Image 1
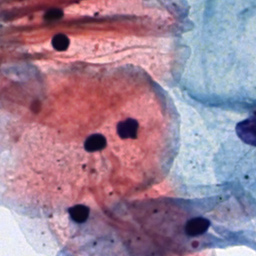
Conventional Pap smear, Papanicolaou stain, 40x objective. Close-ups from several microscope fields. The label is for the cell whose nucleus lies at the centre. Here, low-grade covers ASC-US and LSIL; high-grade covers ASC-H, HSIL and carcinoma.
Seen here: negative (NILM).
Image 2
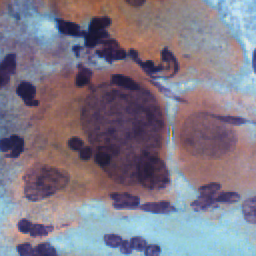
Low-grade.
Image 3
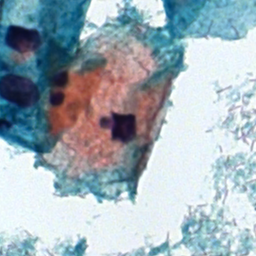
Read as negative (NILM).
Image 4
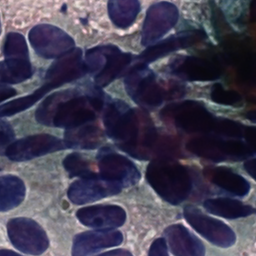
Read as high-grade squamous abnormality (ASC-H, HSIL or carcinoma).
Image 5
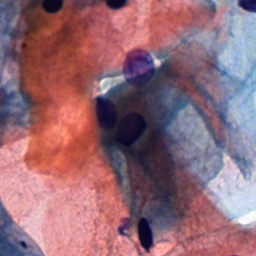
Read as negative (NILM).